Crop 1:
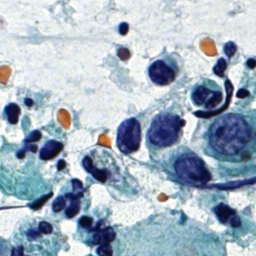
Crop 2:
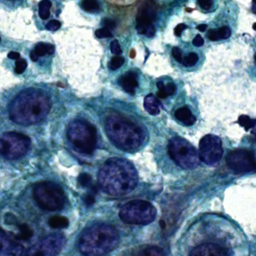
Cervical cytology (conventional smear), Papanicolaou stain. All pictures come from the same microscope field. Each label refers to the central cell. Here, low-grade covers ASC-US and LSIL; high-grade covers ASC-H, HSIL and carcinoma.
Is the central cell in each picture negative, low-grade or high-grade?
Crop 1: high-grade range, ASC-H to squamous cell carcinoma
Crop 2: high-grade range, ASC-H to squamous cell carcinoma